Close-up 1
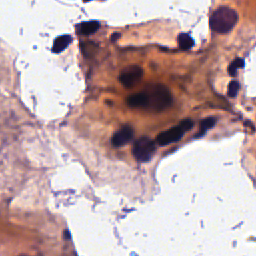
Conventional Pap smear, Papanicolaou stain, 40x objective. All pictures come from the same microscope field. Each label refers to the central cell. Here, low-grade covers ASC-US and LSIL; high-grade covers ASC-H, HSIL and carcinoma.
Grade: NILM
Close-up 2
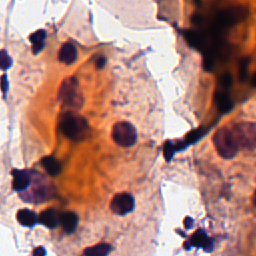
Grade: NILM
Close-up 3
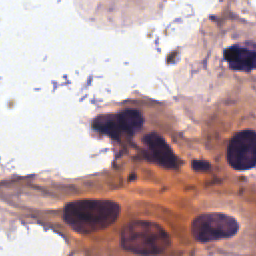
Grade: low-grade (ASC-US or LSIL)